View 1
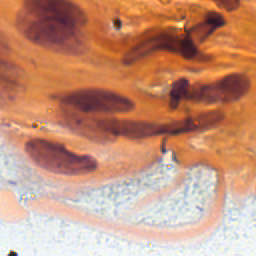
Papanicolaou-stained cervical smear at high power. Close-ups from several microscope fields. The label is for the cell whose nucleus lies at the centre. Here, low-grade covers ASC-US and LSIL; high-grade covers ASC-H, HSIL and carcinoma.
Low-grade range, ASC-US to LSIL.
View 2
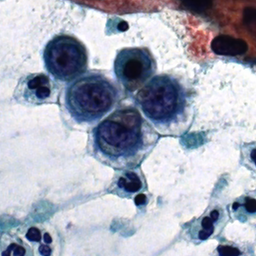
Interpretation: high-grade (ASC-H or worse).
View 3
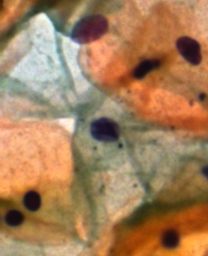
Read as negative for intraepithelial lesion or malignancy (NILM).
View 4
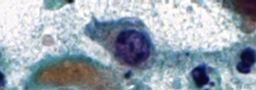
Interpretation: high-grade (ASC-H or worse).
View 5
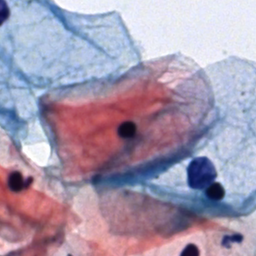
Interpretation: negative for intraepithelial lesion or malignancy (NILM).